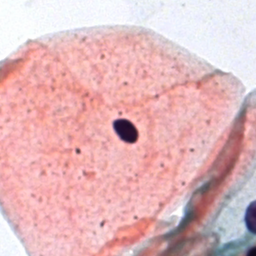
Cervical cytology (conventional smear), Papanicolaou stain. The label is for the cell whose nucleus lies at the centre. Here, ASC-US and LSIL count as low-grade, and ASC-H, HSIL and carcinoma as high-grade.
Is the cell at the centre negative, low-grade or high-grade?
Read as negative (NILM).